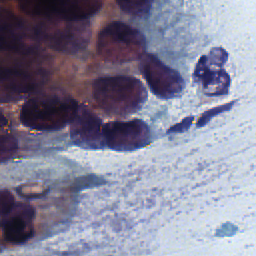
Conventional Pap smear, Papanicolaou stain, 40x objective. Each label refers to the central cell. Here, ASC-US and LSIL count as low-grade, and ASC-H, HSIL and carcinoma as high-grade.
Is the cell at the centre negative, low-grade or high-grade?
Interpretation: high-grade range, ASC-H to squamous cell carcinoma.